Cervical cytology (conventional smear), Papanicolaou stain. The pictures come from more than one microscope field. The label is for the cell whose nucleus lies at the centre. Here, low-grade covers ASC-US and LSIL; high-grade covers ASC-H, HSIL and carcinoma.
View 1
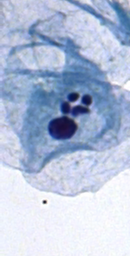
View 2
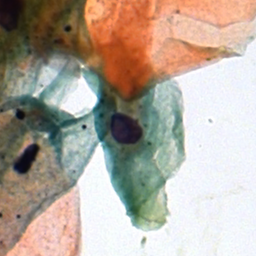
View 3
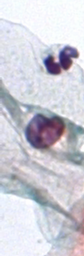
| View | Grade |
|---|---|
| 1 | negative (NILM) |
| 2 | negative (NILM) |
| 3 | negative (NILM) |